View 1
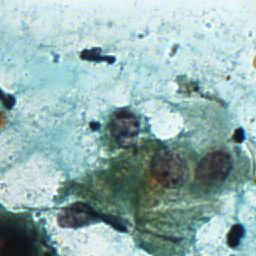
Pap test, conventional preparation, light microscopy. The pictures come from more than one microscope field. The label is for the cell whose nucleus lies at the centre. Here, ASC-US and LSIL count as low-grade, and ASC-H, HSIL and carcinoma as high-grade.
{"grade": "high-grade"}
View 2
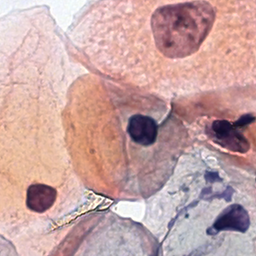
{"grade": "NILM"}